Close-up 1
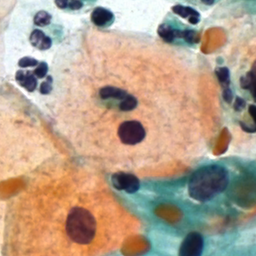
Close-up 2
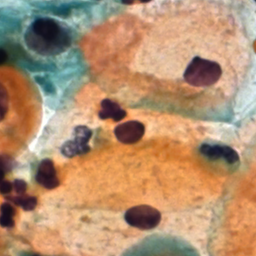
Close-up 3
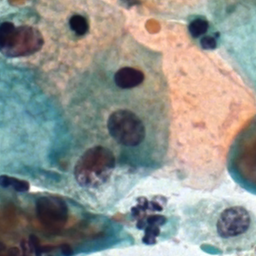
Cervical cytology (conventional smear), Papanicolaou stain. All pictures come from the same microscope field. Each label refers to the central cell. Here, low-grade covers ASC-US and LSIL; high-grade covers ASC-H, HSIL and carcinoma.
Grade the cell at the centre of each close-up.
Close-up 1: NILM
Close-up 2: NILM
Close-up 3: NILM